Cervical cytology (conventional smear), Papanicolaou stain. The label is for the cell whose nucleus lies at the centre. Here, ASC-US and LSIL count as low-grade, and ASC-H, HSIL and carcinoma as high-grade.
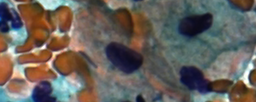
Classified as NILM.